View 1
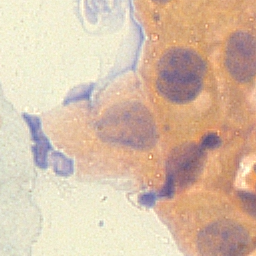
Conventional Pap smear, Papanicolaou stain, 40x objective.
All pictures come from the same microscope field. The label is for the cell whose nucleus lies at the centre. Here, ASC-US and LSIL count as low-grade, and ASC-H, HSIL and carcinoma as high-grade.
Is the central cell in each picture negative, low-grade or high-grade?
Low-grade (ASC-US or LSIL).
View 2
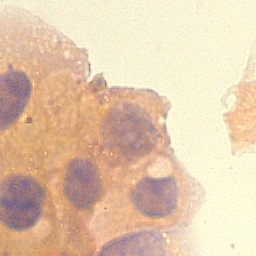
Read as low-grade (ASC-US or LSIL).
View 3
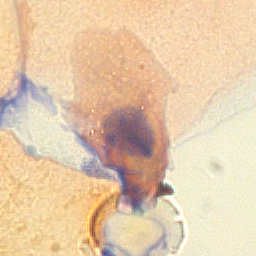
Classified as low-grade (ASC-US or LSIL).
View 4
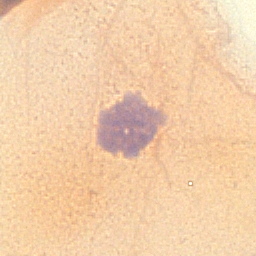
Interpretation: negative (NILM).
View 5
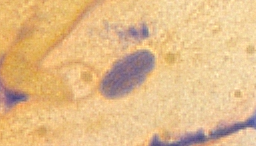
Negative (NILM).